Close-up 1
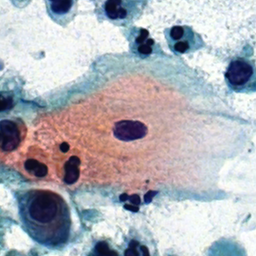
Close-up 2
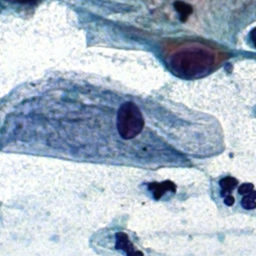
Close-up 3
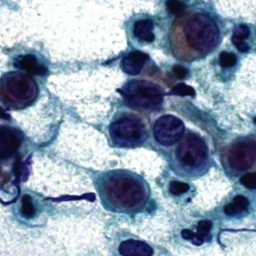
Papanicolaou-stained cervical smear at high power.
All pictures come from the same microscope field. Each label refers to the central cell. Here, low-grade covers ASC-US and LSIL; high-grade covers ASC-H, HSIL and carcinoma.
Close-up 1: negative (NILM)
Close-up 2: negative (NILM)
Close-up 3: high-grade squamous abnormality (ASC-H, HSIL or carcinoma)